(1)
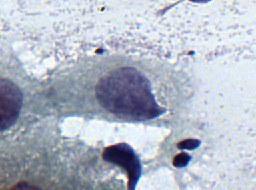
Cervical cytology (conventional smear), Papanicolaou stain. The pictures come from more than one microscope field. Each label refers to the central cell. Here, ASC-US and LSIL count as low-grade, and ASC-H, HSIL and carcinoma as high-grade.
Grade: high-grade
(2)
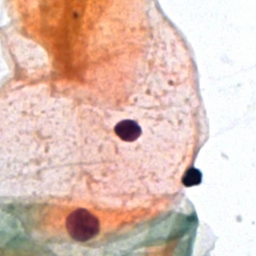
Grade: negative (NILM)
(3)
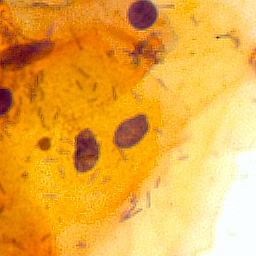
Grade: negative (NILM)
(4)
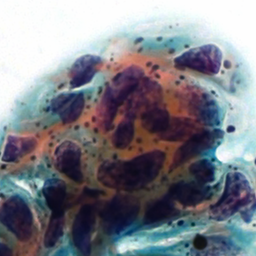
Grade: high-grade